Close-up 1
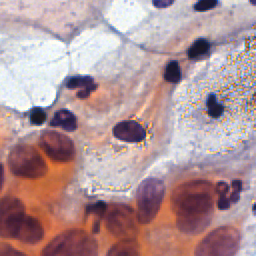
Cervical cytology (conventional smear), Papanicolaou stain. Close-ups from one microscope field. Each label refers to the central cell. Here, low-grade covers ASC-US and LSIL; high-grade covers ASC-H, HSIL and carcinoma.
Interpretation: negative (NILM).
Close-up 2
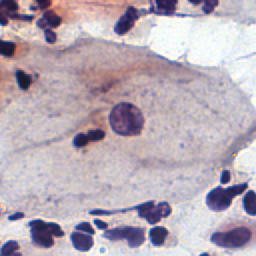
Negative (NILM).
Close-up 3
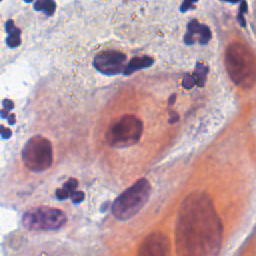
Negative (NILM).
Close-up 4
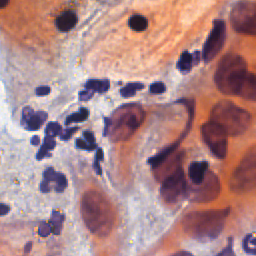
Read as negative (NILM).